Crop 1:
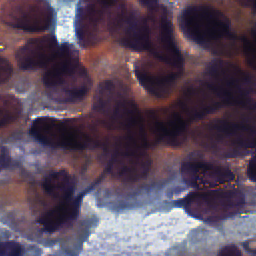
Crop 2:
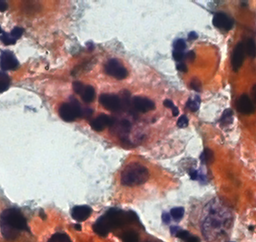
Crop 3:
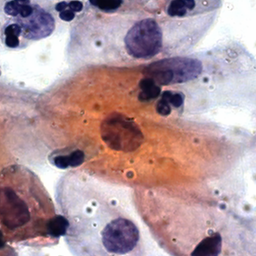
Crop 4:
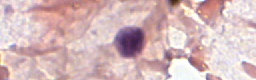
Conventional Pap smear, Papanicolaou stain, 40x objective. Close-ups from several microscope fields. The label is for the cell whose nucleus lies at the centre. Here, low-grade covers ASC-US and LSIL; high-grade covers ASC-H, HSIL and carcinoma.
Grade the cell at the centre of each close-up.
Crop 1: high-grade squamous abnormality (ASC-H, HSIL or carcinoma)
Crop 2: atypical or low-grade squamous change (ASC-US or LSIL)
Crop 3: negative for intraepithelial lesion or malignancy (NILM)
Crop 4: negative for intraepithelial lesion or malignancy (NILM)